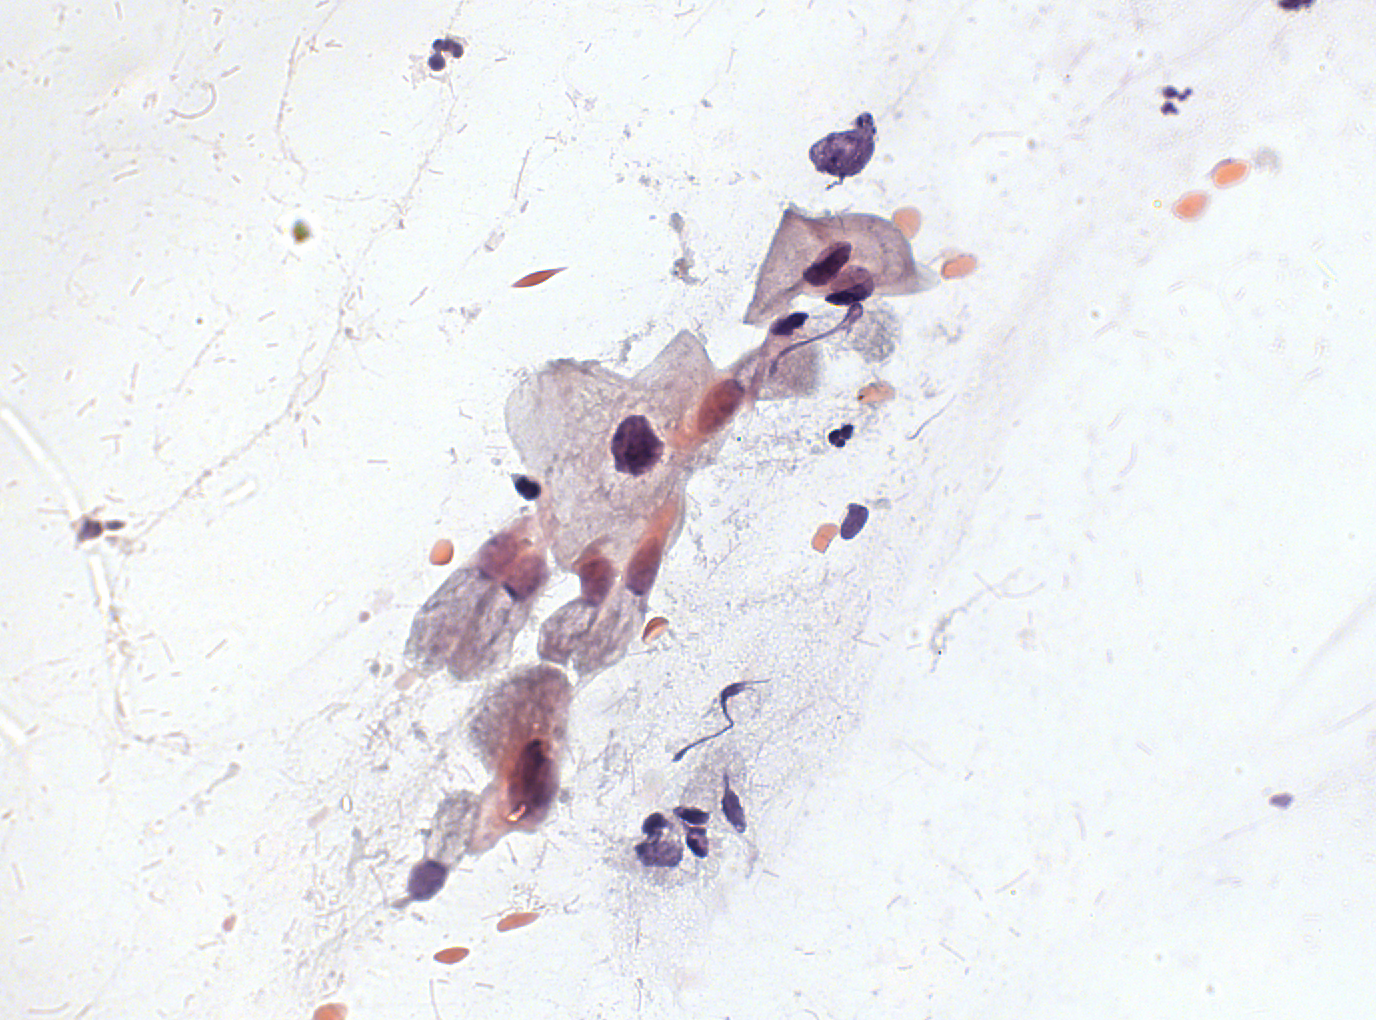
Cervical cytology (conventional smear), Papanicolaou stain.
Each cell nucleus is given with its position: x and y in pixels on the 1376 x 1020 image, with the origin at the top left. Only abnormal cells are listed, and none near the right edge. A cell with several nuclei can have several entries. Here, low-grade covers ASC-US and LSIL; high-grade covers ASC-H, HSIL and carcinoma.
- x=829, y=262: low-grade range, ASC-US to LSIL
- x=851, y=287: low-grade range, ASC-US to LSIL
- x=639, y=440: low-grade range, ASC-US to LSIL
- x=532, y=781: low-grade range, ASC-US to LSIL
Highest grade among these cells: low-grade (ASC-US or LSIL).